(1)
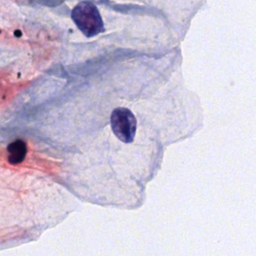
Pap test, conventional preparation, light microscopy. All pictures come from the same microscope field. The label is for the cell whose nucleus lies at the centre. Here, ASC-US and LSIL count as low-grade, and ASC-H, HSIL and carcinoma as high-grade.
{"grade": "NILM"}
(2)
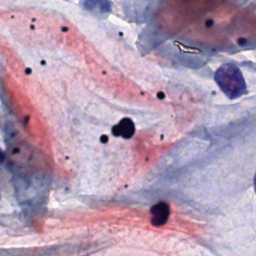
{"grade": "NILM"}
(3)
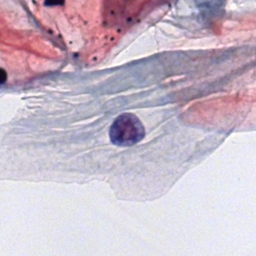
{"grade": "NILM"}
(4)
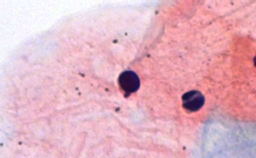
{"grade": "NILM"}
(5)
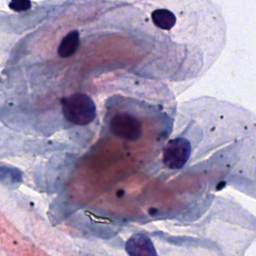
{"grade": "NILM"}